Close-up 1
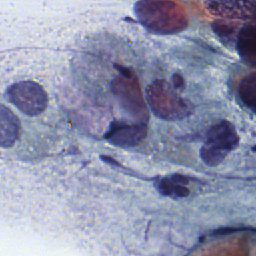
Papanicolaou-stained cervical smear at high power.
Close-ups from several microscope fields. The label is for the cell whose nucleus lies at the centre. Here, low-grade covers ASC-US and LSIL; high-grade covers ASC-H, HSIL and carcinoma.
High-grade (ASC-H or worse).
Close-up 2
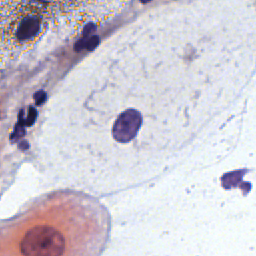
Read as negative (NILM).
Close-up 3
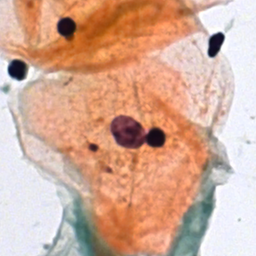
Read as negative (NILM).
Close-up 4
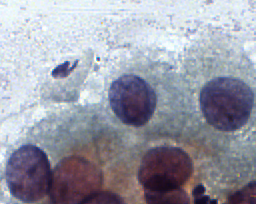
Interpretation: high-grade (ASC-H or worse).
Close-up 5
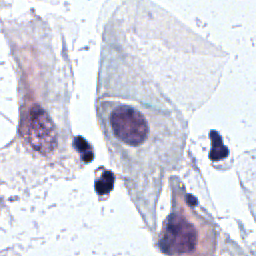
Read as negative (NILM).